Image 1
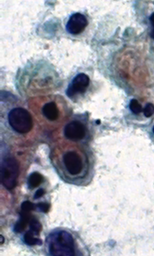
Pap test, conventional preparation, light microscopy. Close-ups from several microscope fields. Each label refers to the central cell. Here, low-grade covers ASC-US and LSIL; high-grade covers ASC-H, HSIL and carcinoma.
Grade: high-grade range, ASC-H to squamous cell carcinoma
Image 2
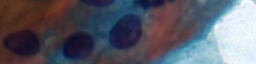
Grade: negative (NILM)
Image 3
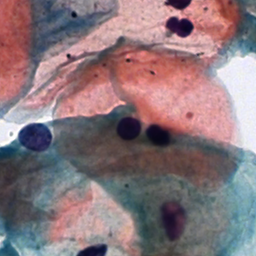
Grade: negative (NILM)
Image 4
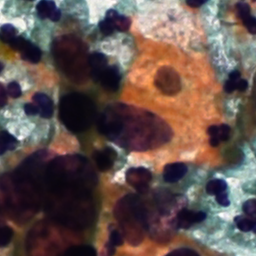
Grade: high-grade range, ASC-H to squamous cell carcinoma
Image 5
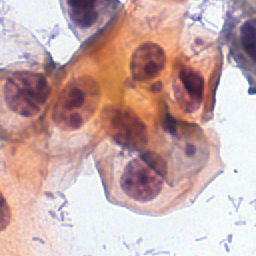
Grade: low-grade range, ASC-US to LSIL
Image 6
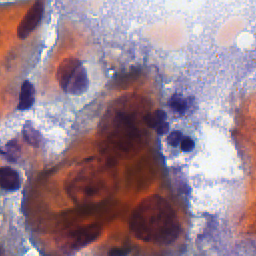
Grade: low-grade range, ASC-US to LSIL
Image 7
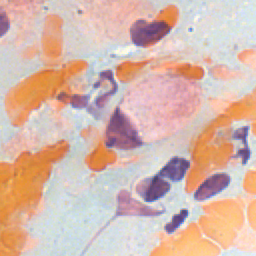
Grade: negative (NILM)
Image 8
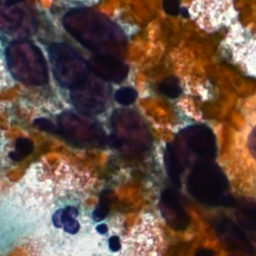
Grade: high-grade range, ASC-H to squamous cell carcinoma